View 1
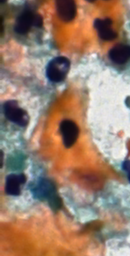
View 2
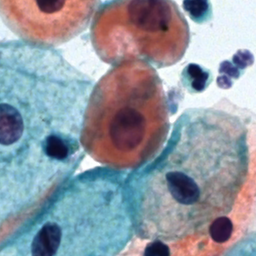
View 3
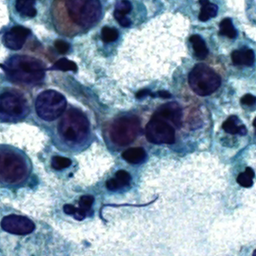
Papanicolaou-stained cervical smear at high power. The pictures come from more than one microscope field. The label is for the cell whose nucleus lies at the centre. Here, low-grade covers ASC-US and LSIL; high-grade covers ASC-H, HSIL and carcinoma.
{"view_1": "NILM", "view_2": "NILM", "view_3": "high-grade"}